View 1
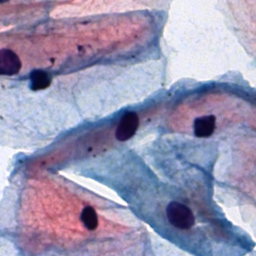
Conventional Pap smear, Papanicolaou stain, 40x objective.
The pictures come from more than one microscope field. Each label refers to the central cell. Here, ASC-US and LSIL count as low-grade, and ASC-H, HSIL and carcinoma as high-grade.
{"grade": "NILM"}
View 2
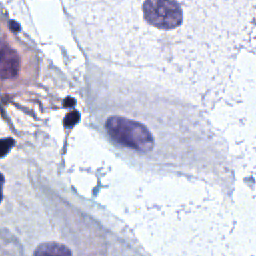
{"grade": "NILM"}
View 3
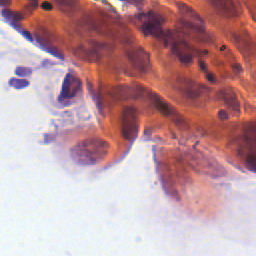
{"grade": "low-grade"}
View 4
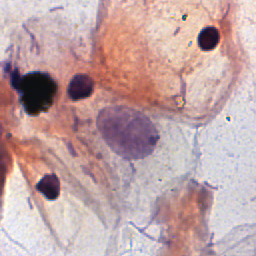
{"grade": "low-grade"}
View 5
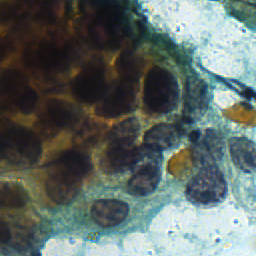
{"grade": "high-grade"}